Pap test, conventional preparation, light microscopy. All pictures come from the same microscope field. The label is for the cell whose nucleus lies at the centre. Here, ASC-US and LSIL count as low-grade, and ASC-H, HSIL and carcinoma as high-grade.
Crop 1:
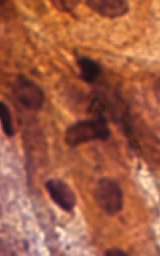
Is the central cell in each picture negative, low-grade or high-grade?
Seen here: negative (NILM).
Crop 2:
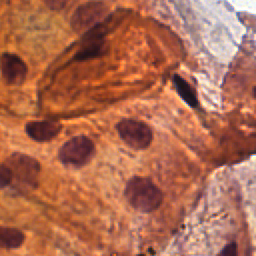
Negative (NILM).
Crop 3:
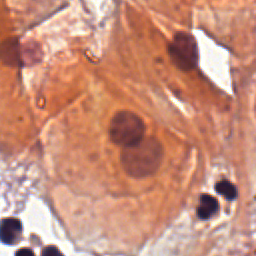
Read as negative (NILM).
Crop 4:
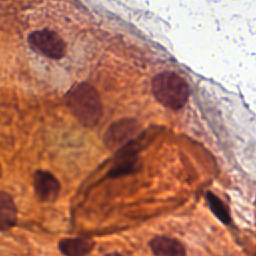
Classified as negative (NILM).
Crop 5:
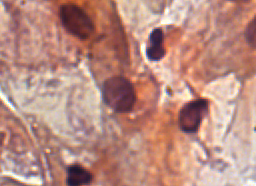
Interpretation: negative (NILM).
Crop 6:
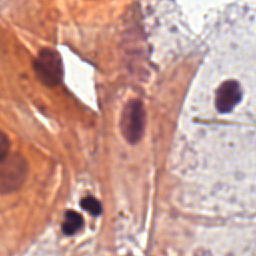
Negative (NILM).
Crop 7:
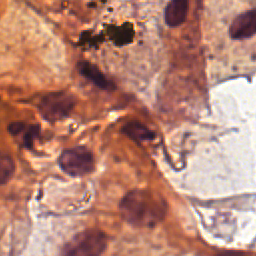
Read as negative (NILM).
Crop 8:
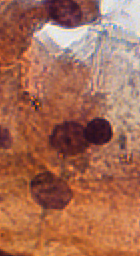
Read as negative (NILM).